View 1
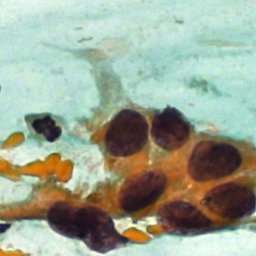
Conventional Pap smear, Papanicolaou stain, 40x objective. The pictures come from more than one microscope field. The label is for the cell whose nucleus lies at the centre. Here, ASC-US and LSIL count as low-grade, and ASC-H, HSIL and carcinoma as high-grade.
Interpretation: high-grade (ASC-H or worse).
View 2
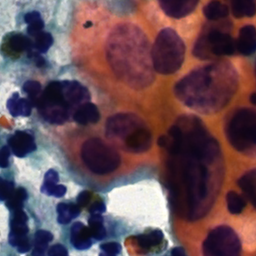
Seen here: high-grade (ASC-H or worse).
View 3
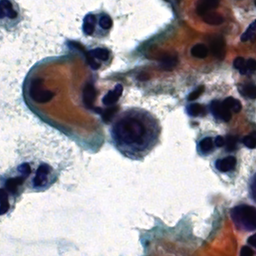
Read as high-grade (ASC-H or worse).
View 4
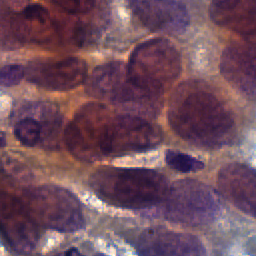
Read as high-grade (ASC-H or worse).
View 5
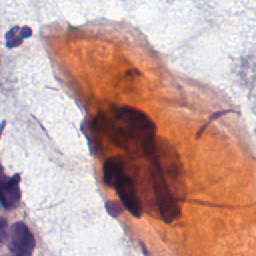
Atypical or low-grade squamous change (ASC-US or LSIL).
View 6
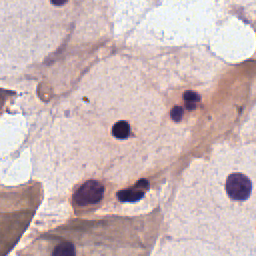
Seen here: NILM.